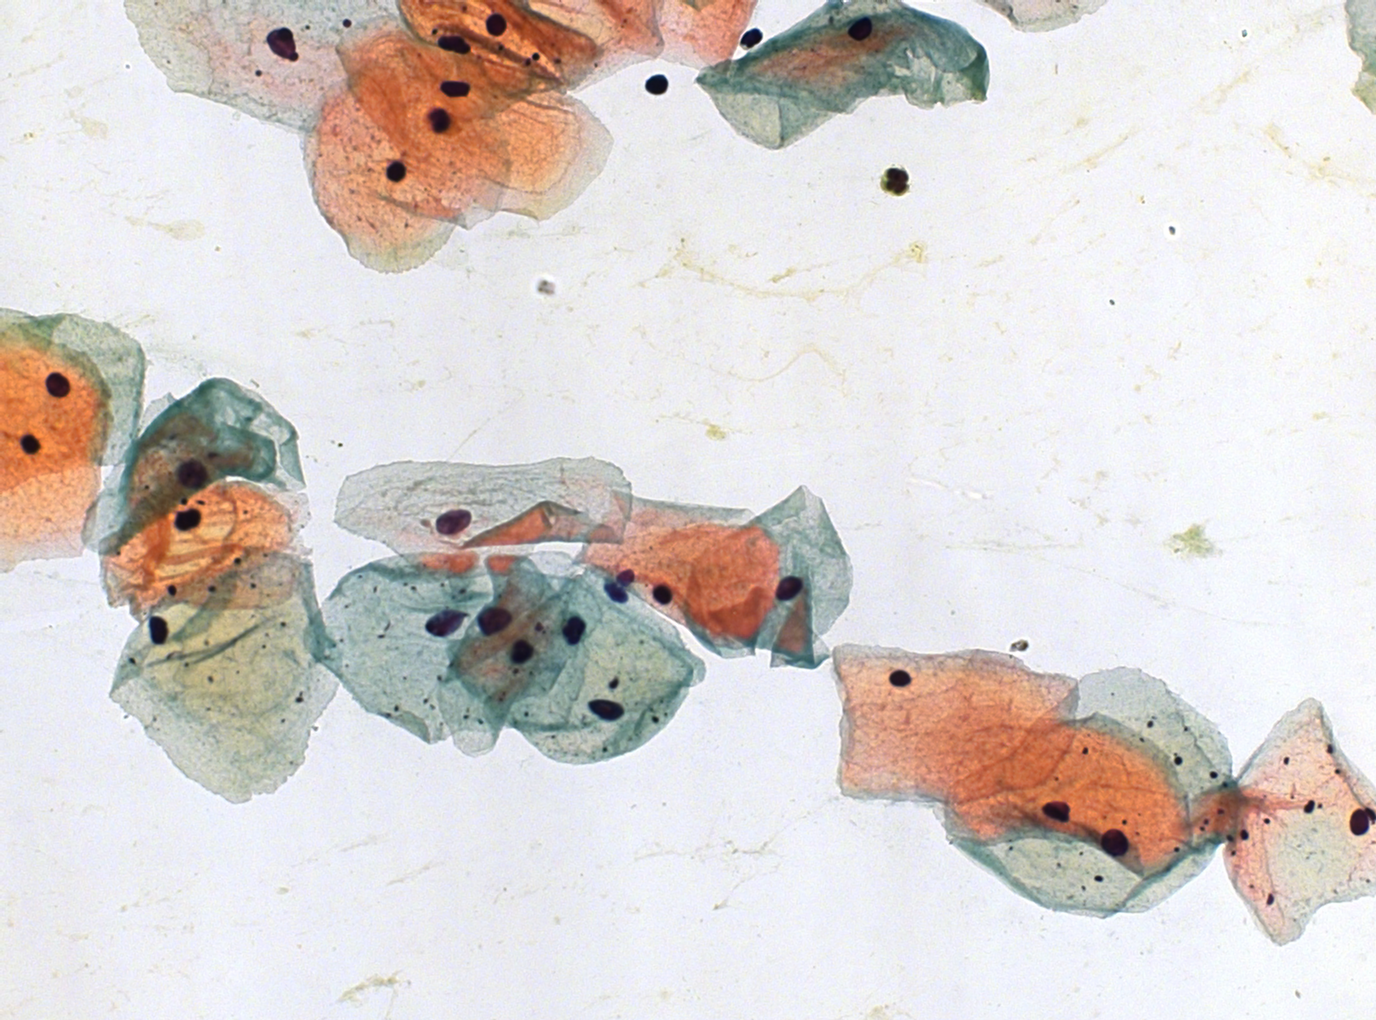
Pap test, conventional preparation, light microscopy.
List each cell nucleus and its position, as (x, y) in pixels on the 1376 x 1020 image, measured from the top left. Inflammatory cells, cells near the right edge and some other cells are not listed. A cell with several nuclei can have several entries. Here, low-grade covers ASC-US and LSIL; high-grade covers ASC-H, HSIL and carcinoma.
Negative (NILM): (493, 25); (857, 29); (277, 41); (449, 88); (402, 167); (59, 389); (190, 466); (457, 511); (185, 529); (782, 584); (664, 590); (489, 615); (444, 623); (153, 635); (525, 655); (898, 676); (610, 710); (1054, 810); (1117, 850)
Highest grade among these cells: negative for intraepithelial lesion or malignancy (NILM).